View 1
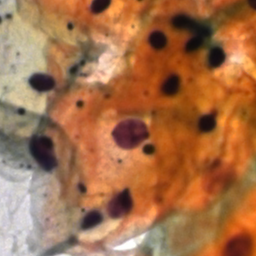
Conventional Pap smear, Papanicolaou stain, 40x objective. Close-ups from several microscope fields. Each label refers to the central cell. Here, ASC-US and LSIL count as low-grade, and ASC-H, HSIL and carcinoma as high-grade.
Read as NILM.
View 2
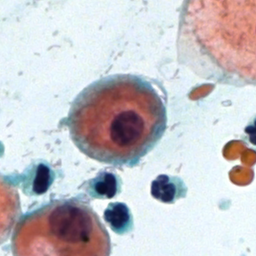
Read as NILM.